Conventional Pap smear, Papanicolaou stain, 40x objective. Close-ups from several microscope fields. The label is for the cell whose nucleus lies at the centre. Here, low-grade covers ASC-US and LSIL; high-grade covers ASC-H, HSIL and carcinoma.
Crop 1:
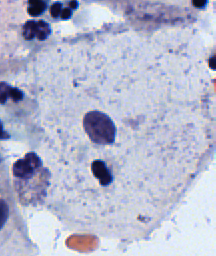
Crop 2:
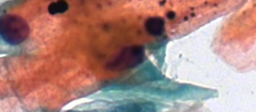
Crop 1: negative for intraepithelial lesion or malignancy (NILM)
Crop 2: negative for intraepithelial lesion or malignancy (NILM)